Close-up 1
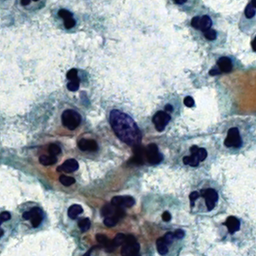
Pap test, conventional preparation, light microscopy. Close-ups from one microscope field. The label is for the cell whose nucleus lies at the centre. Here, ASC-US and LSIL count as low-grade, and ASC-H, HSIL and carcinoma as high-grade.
Interpretation: high-grade.
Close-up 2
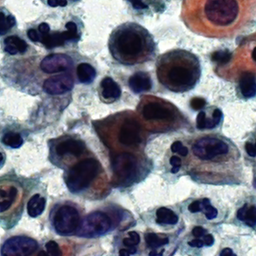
High-grade.
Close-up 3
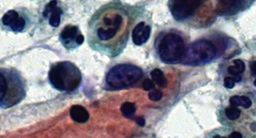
Seen here: high-grade.
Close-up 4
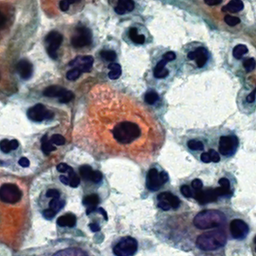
Classified as low-grade.
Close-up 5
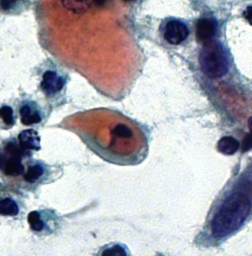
Classified as low-grade.